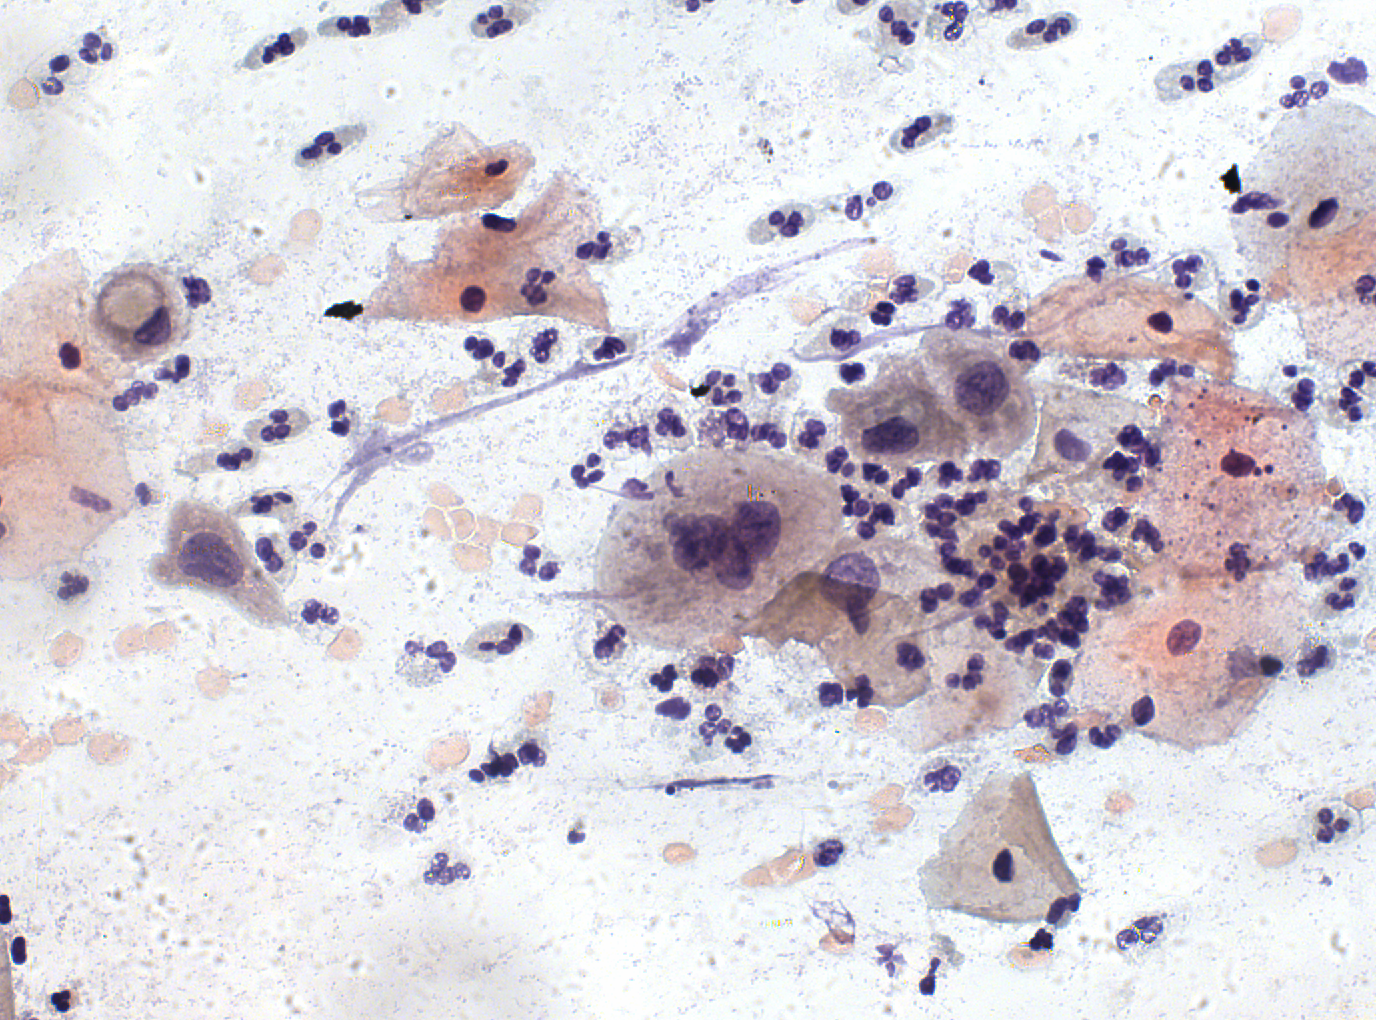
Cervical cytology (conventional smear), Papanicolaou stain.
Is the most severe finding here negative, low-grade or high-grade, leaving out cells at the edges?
Low-grade range, ASC-US to LSIL.
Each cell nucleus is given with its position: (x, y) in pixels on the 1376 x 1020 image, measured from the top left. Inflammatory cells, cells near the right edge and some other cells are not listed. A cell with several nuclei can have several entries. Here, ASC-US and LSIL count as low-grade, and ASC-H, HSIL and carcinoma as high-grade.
- (498, 168): NILM
- (502, 220): NILM
- (469, 300): NILM
- (1167, 320): NILM
- (158, 329): NILM
- (67, 353): NILM
- (987, 395): low-grade
- (895, 444): low-grade
- (1069, 450): NILM
- (1233, 457): NILM
- (765, 529): low-grade
- (699, 541): low-grade
- (219, 545): low-grade
- (750, 566): low-grade
- (854, 589): low-grade
- (1183, 624): NILM
- (1145, 715): NILM
- (1009, 864): NILM
Listed nuclei by grade: 11 NILM and 7 low-grade.